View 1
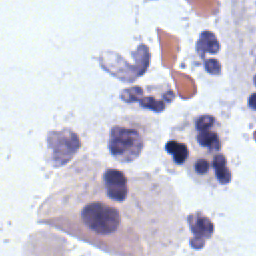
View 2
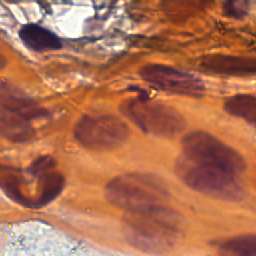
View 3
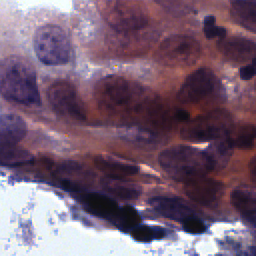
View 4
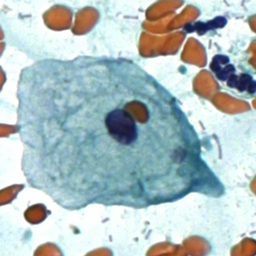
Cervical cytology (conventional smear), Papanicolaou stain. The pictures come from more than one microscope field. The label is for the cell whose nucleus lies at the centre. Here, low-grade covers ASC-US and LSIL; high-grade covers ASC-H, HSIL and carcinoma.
View 1: negative for intraepithelial lesion or malignancy (NILM)
View 2: atypical or low-grade squamous change (ASC-US or LSIL)
View 3: high-grade range, ASC-H to squamous cell carcinoma
View 4: negative for intraepithelial lesion or malignancy (NILM)